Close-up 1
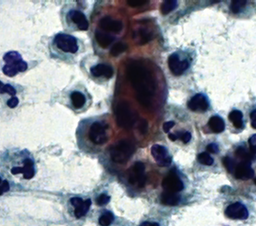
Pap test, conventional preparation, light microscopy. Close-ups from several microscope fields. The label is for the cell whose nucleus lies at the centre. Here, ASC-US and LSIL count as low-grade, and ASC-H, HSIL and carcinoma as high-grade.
Seen here: high-grade.
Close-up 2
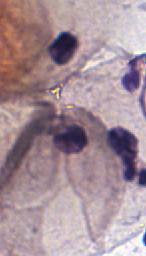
Seen here: negative (NILM).
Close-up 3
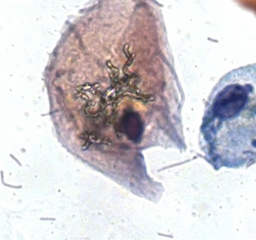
Seen here: negative (NILM).
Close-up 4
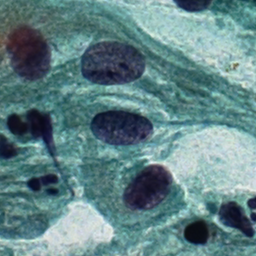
Read as atypical or low-grade squamous change (ASC-US or LSIL).
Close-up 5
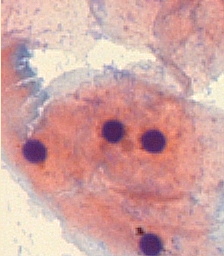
Classified as negative (NILM).
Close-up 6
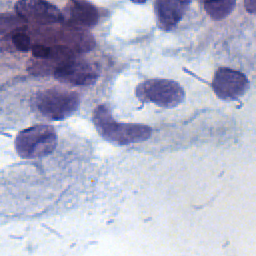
Read as negative (NILM).
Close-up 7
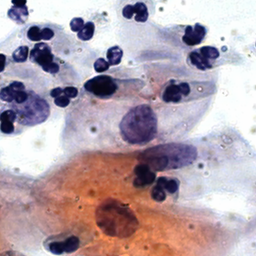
Seen here: negative (NILM).
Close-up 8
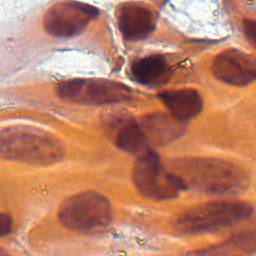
Interpretation: atypical or low-grade squamous change (ASC-US or LSIL).